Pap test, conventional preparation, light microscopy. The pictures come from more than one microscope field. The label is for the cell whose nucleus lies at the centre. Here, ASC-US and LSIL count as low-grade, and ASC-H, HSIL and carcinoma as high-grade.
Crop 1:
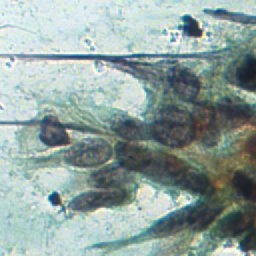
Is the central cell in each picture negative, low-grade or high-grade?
Read as high-grade (ASC-H or worse).
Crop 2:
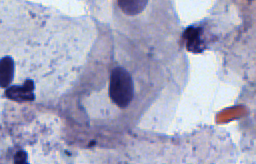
Read as negative (NILM).
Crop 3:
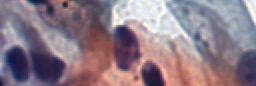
Read as negative (NILM).
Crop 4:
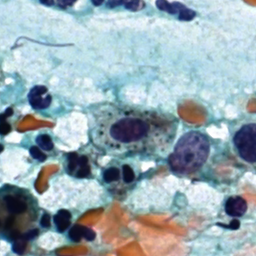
Read as high-grade (ASC-H or worse).
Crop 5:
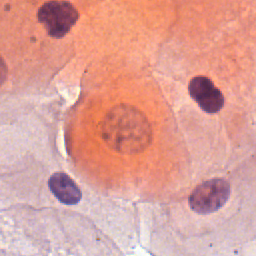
Seen here: low-grade.